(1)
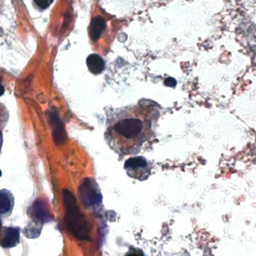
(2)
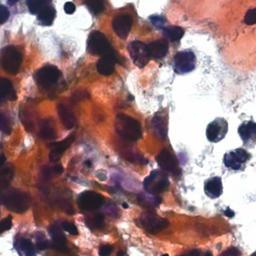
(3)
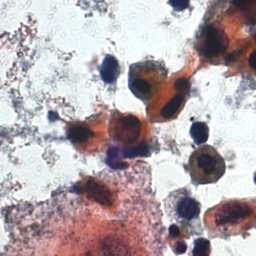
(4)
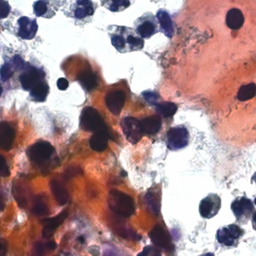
Cervical cytology (conventional smear), Papanicolaou stain.
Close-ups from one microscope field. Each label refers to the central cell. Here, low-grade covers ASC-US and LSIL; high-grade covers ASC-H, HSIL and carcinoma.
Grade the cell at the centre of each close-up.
Image 1: low-grade
Image 2: low-grade
Image 3: high-grade (ASC-H or worse)
Image 4: high-grade (ASC-H or worse)